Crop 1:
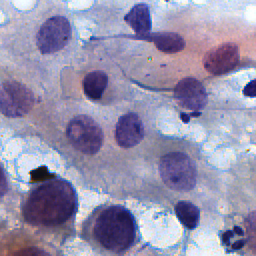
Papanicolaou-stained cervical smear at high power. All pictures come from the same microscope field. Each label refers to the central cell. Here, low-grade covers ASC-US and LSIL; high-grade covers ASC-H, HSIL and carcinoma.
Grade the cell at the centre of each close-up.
Negative (NILM).
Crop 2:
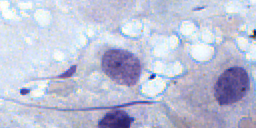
Seen here: negative (NILM).
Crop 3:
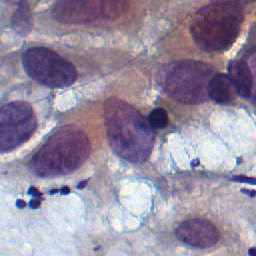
Seen here: high-grade squamous abnormality (ASC-H, HSIL or carcinoma).
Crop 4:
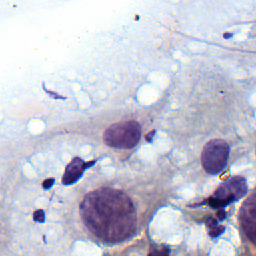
Classified as negative (NILM).
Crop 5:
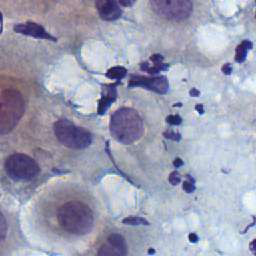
Read as negative (NILM).